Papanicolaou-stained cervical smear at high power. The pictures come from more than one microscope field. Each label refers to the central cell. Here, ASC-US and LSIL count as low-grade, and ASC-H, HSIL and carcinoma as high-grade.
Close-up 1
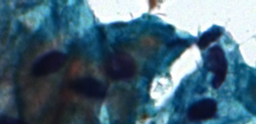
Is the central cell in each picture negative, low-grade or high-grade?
Seen here: NILM.
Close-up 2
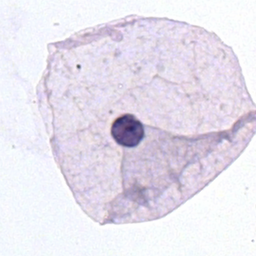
Read as NILM.
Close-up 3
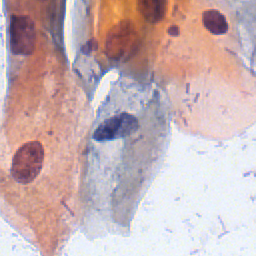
Seen here: NILM.